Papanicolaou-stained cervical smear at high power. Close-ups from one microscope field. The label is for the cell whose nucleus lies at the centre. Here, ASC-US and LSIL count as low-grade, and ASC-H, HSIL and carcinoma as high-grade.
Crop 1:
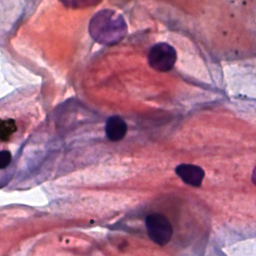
Read as NILM.
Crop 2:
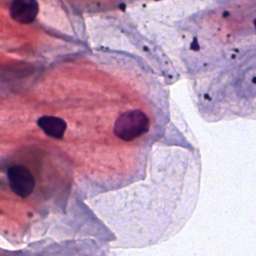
Classified as NILM.
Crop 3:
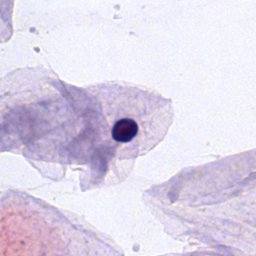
NILM.